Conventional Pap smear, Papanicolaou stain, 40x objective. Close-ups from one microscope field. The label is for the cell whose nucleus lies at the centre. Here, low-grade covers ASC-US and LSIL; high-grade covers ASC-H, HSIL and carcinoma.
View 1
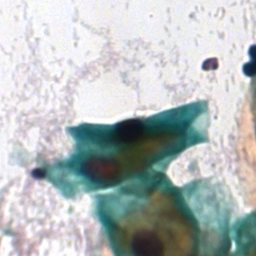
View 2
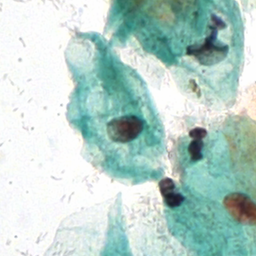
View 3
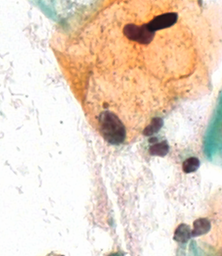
View 1: negative (NILM)
View 2: negative (NILM)
View 3: negative (NILM)